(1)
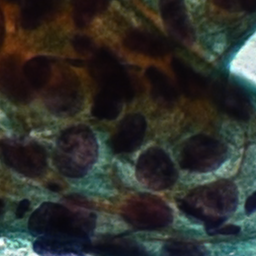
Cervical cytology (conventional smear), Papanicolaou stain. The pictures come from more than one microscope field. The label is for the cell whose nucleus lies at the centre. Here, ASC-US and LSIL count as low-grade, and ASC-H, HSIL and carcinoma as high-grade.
Seen here: high-grade squamous abnormality (ASC-H, HSIL or carcinoma).
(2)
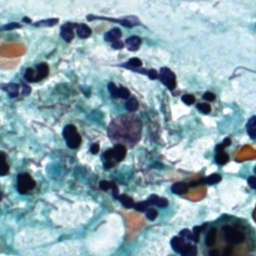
Negative (NILM).
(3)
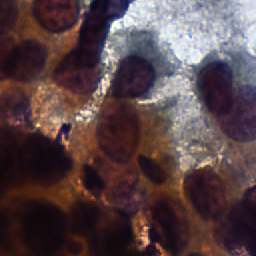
Seen here: high-grade squamous abnormality (ASC-H, HSIL or carcinoma).
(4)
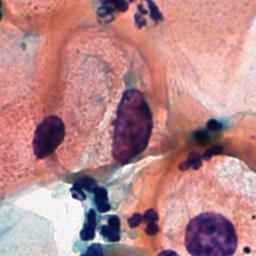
Interpretation: atypical or low-grade squamous change (ASC-US or LSIL).
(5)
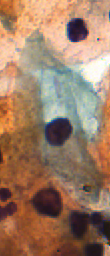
Read as negative (NILM).
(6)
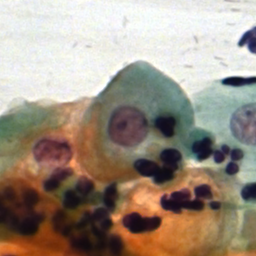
Atypical or low-grade squamous change (ASC-US or LSIL).